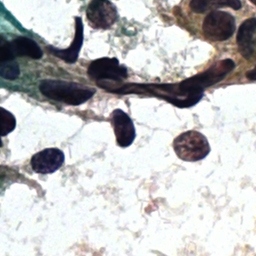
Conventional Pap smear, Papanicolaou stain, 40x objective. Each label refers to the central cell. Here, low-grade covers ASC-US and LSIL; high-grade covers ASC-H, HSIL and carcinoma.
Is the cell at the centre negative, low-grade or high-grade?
Interpretation: high-grade range, ASC-H to squamous cell carcinoma.